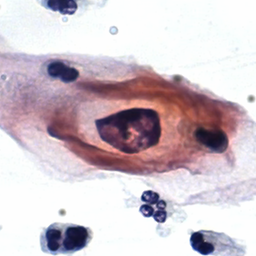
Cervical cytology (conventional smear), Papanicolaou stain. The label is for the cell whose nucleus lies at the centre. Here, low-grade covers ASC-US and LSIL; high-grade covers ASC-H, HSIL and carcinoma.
Seen here: atypical or low-grade squamous change (ASC-US or LSIL).